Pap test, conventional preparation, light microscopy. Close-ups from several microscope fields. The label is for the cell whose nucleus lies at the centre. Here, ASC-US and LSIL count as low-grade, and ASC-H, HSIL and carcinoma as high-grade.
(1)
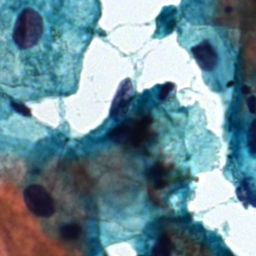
Grade: negative for intraepithelial lesion or malignancy (NILM)
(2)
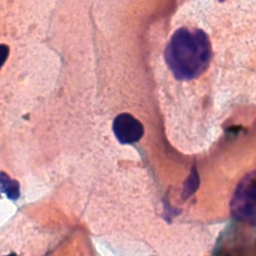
Grade: negative for intraepithelial lesion or malignancy (NILM)
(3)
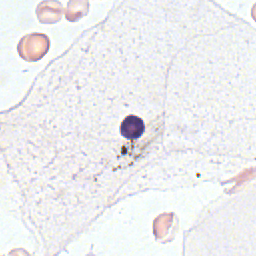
Grade: negative for intraepithelial lesion or malignancy (NILM)